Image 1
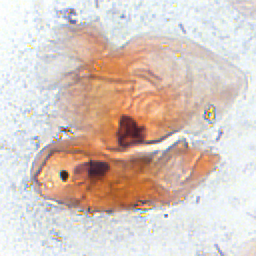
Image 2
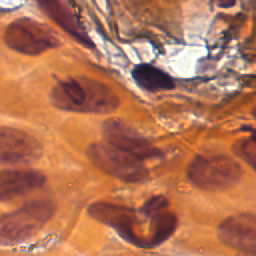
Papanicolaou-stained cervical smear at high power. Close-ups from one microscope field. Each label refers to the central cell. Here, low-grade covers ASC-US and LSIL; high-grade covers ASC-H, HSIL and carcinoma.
Image 1: negative (NILM)
Image 2: low-grade (ASC-US or LSIL)